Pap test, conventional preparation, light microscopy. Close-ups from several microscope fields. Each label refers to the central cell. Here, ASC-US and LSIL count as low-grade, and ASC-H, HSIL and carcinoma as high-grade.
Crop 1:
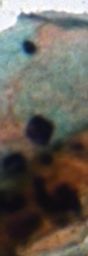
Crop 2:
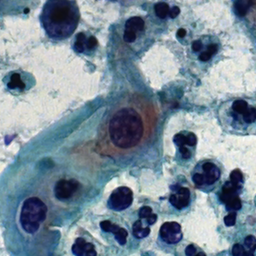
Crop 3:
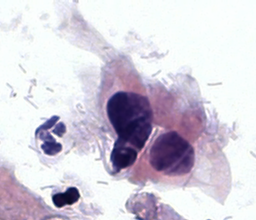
Crop 1: negative for intraepithelial lesion or malignancy (NILM)
Crop 2: low-grade
Crop 3: low-grade